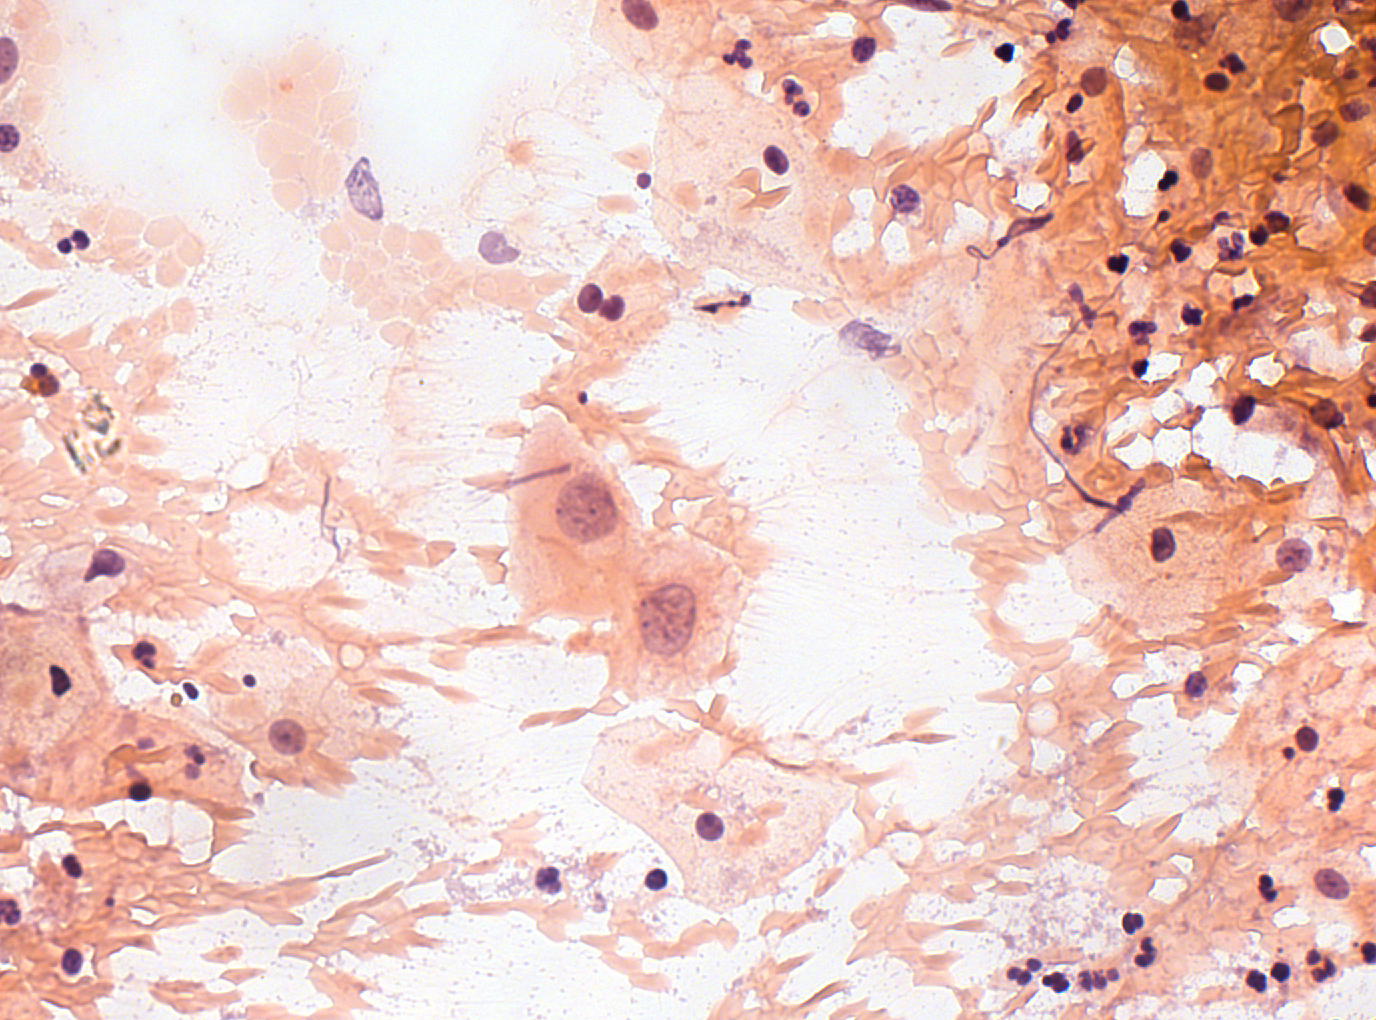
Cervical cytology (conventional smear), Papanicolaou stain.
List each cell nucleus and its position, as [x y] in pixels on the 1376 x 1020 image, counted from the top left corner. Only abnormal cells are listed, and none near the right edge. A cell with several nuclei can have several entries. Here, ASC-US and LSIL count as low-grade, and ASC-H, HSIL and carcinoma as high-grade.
- [587 515]: low-grade range, ASC-US to LSIL
- [665 619]: low-grade range, ASC-US to LSIL
Most severe finding listed: low-grade (ASC-US or LSIL).